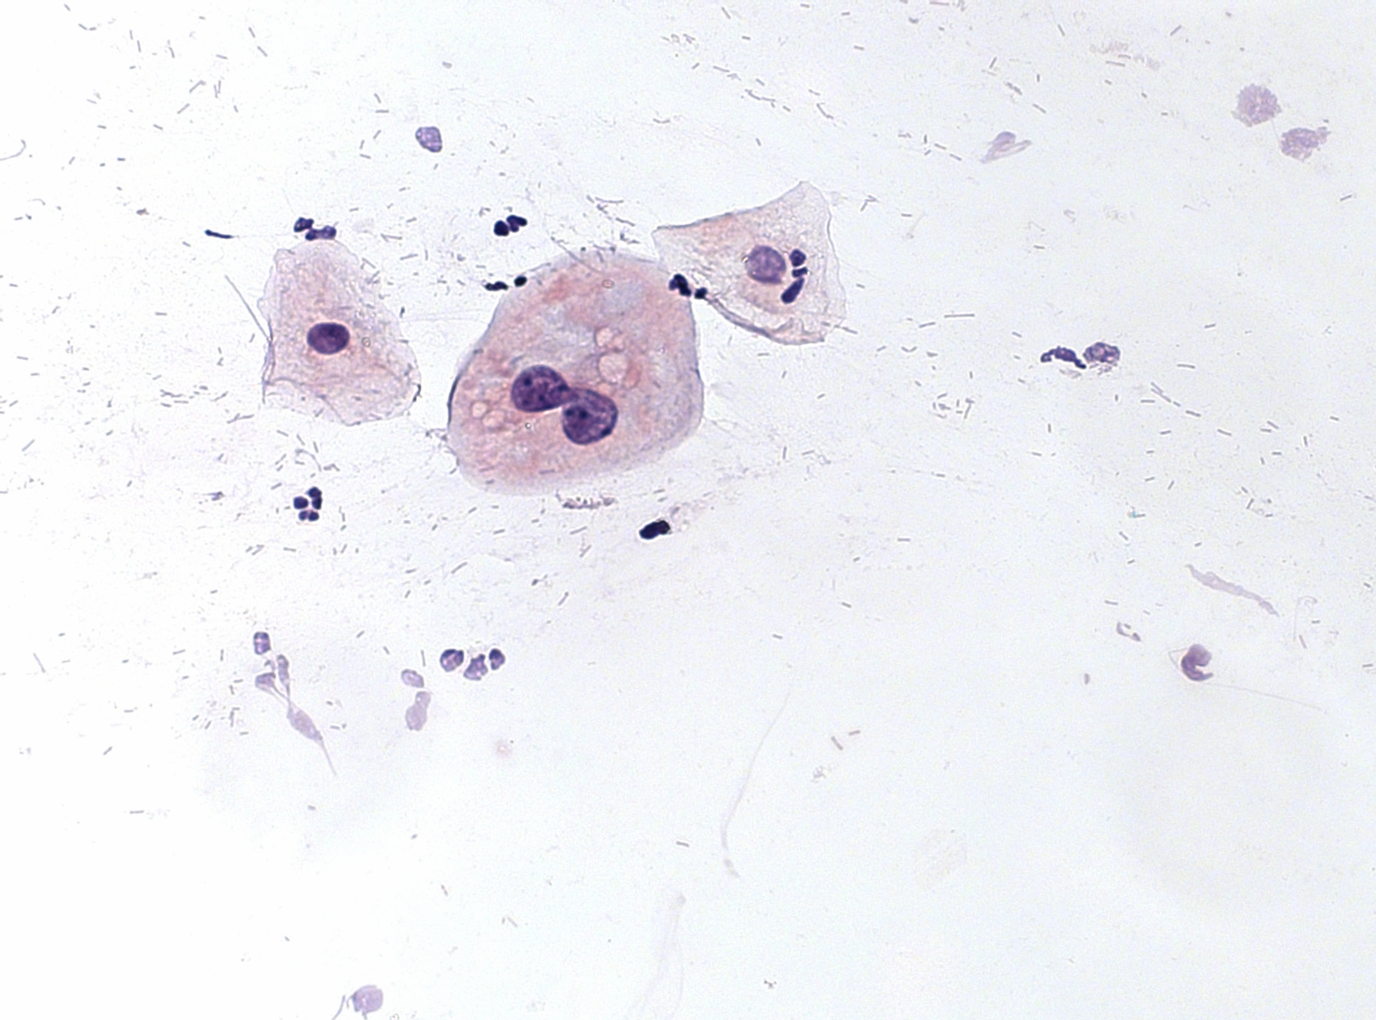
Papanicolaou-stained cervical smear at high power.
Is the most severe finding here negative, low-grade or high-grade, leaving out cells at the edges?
Low-grade range, ASC-US to LSIL.
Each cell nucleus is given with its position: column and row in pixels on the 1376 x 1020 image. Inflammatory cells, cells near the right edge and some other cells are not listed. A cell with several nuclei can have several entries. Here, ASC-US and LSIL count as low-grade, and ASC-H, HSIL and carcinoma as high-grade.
Low-grade (ASC-US or LSIL): column 535, row 383; column 593, row 418
NILM: column 760, row 267; column 323, row 333
Listed nuclei by grade: 2 NILM and 2 low-grade.